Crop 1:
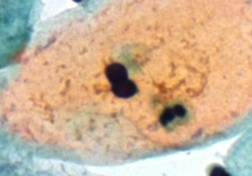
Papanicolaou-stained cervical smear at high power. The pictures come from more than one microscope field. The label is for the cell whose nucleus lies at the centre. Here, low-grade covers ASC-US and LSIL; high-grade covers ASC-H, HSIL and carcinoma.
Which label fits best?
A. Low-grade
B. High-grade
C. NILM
C. NILM
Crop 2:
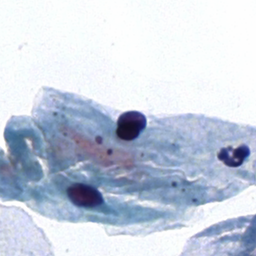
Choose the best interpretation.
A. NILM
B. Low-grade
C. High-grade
A. NILM